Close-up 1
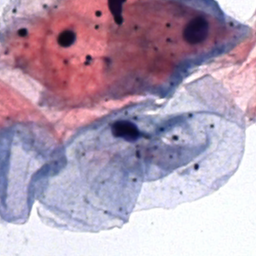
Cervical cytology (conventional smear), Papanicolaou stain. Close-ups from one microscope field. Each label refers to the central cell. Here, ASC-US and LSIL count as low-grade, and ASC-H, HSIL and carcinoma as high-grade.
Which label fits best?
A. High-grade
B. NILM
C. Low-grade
B. NILM
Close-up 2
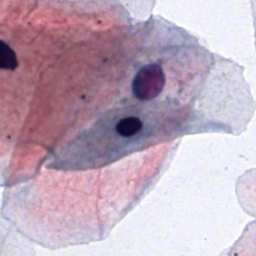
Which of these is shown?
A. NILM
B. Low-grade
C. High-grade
A. NILM